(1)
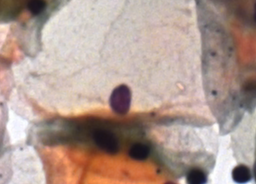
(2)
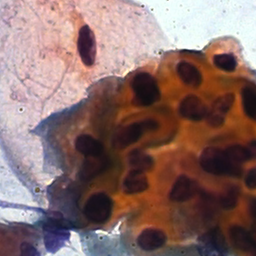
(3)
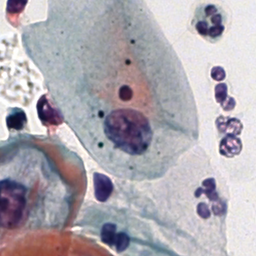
Pap test, conventional preparation, light microscopy.
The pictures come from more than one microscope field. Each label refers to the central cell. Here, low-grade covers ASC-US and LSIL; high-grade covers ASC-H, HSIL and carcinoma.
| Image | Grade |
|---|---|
| 1 | negative (NILM) |
| 2 | atypical or low-grade squamous change (ASC-US or LSIL) |
| 3 | atypical or low-grade squamous change (ASC-US or LSIL) |